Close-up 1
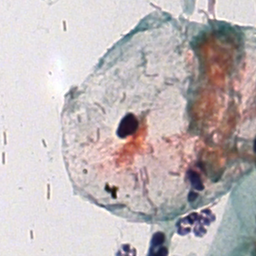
Cervical cytology (conventional smear), Papanicolaou stain.
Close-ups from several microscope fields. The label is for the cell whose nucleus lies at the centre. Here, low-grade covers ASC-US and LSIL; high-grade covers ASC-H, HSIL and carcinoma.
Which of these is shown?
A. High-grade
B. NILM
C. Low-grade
B. NILM
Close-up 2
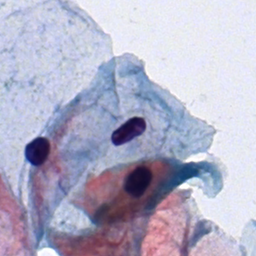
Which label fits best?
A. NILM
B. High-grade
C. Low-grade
A. NILM
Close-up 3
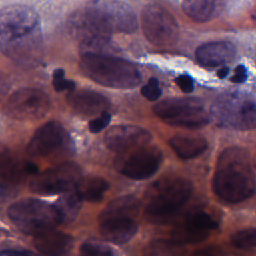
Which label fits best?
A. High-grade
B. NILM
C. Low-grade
A. High-grade